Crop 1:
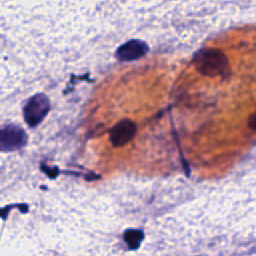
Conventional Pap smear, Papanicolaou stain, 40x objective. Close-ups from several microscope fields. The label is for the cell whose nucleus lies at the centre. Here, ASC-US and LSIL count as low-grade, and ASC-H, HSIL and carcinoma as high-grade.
Classified as negative (NILM).
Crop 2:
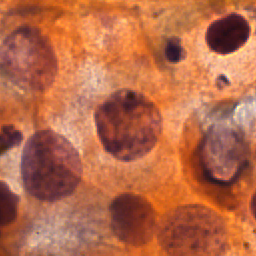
Classified as low-grade range, ASC-US to LSIL.